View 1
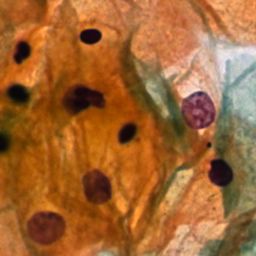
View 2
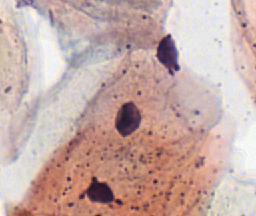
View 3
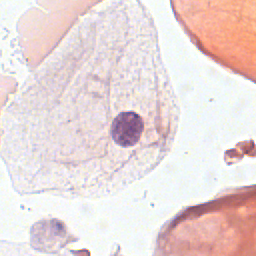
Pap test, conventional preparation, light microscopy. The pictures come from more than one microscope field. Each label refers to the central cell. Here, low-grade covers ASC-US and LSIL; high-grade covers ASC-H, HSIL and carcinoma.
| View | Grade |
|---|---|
| 1 | negative (NILM) |
| 2 | negative (NILM) |
| 3 | negative (NILM) |